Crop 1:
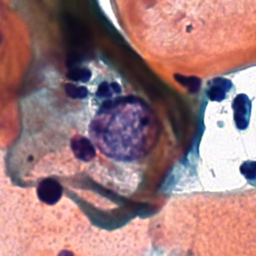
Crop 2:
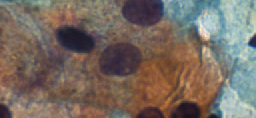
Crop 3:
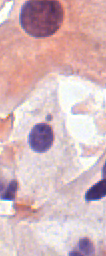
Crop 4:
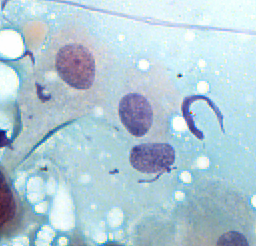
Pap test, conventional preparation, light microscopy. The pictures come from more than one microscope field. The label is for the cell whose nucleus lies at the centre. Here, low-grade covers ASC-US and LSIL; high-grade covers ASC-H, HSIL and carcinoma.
Crop 1: low-grade (ASC-US or LSIL)
Crop 2: negative for intraepithelial lesion or malignancy (NILM)
Crop 3: negative for intraepithelial lesion or malignancy (NILM)
Crop 4: negative for intraepithelial lesion or malignancy (NILM)